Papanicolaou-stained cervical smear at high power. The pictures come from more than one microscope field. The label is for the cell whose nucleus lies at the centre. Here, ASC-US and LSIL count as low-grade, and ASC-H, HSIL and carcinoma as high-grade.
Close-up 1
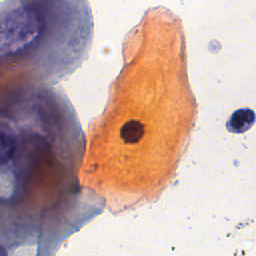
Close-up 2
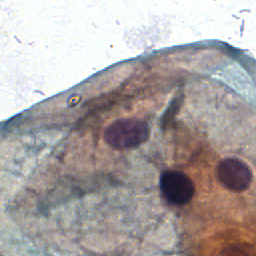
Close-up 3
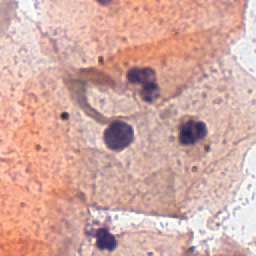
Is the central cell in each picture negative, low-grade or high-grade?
Close-up 1: NILM
Close-up 2: NILM
Close-up 3: NILM